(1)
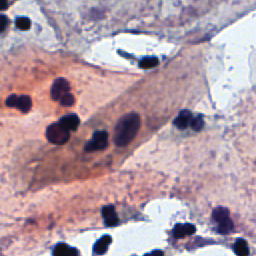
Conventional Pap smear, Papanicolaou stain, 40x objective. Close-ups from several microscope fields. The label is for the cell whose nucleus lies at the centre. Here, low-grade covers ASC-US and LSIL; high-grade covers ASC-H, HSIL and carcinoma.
Grade: negative (NILM)
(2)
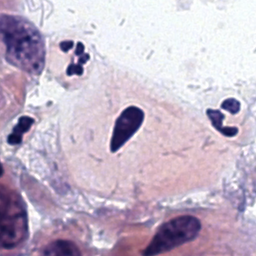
Grade: atypical or low-grade squamous change (ASC-US or LSIL)
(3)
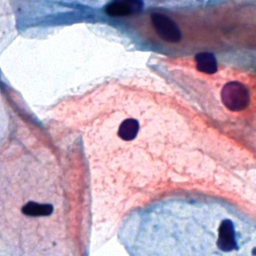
Grade: negative (NILM)
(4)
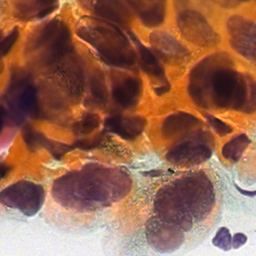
Grade: high-grade squamous abnormality (ASC-H, HSIL or carcinoma)
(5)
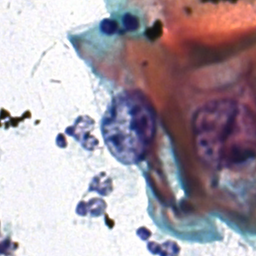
Grade: atypical or low-grade squamous change (ASC-US or LSIL)
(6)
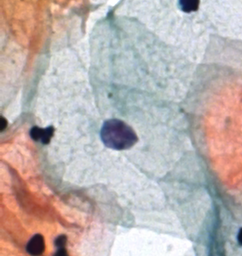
Grade: negative (NILM)
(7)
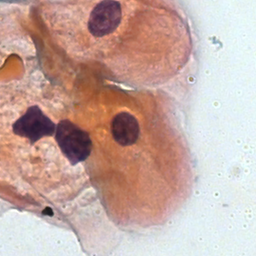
Grade: negative (NILM)
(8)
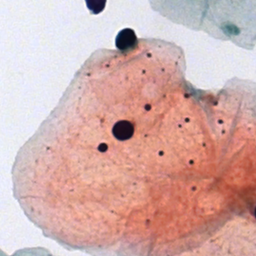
Grade: negative (NILM)